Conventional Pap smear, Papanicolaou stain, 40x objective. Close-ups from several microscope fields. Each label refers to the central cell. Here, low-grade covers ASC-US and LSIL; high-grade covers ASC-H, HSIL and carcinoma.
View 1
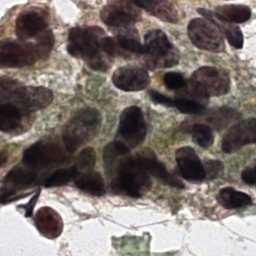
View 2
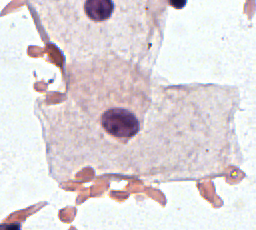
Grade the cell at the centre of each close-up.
View 1: high-grade (ASC-H or worse)
View 2: negative for intraepithelial lesion or malignancy (NILM)